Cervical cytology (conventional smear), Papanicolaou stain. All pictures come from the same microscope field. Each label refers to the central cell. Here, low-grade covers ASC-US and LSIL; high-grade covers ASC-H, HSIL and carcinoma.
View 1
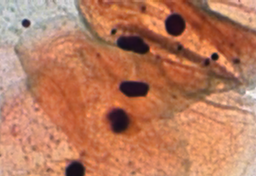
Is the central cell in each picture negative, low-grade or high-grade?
Seen here: negative (NILM).
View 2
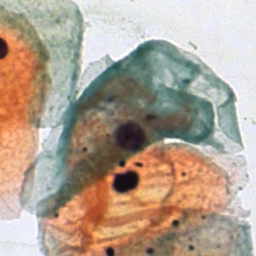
Negative (NILM).
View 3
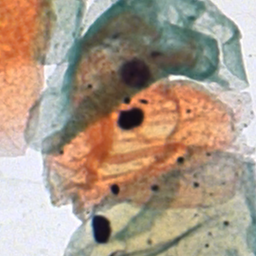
Seen here: negative (NILM).
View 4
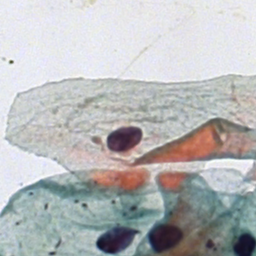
Read as negative (NILM).
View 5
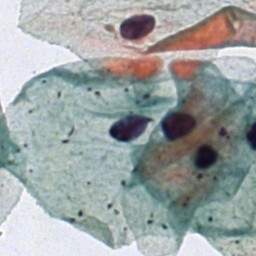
Interpretation: negative (NILM).